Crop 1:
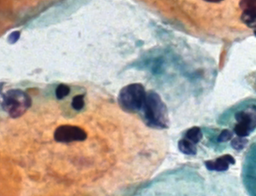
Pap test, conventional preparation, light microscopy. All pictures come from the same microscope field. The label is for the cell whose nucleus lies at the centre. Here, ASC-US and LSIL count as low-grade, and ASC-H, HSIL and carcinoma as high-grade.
{"grade": "NILM"}
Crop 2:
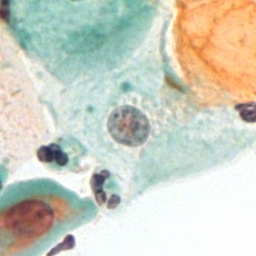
{"grade": "NILM"}
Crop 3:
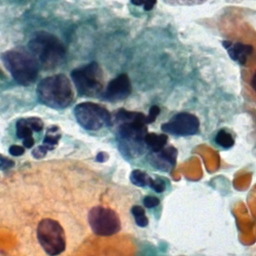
{"grade": "NILM"}
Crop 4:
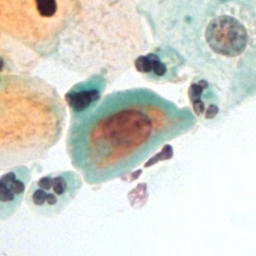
{"grade": "NILM"}
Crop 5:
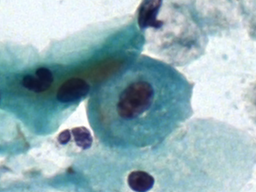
{"grade": "NILM"}